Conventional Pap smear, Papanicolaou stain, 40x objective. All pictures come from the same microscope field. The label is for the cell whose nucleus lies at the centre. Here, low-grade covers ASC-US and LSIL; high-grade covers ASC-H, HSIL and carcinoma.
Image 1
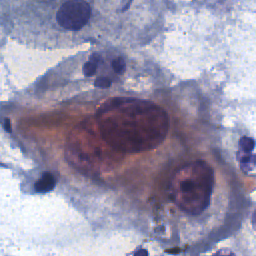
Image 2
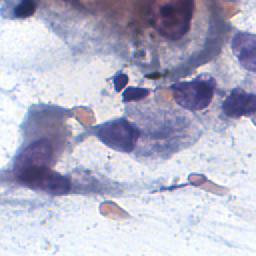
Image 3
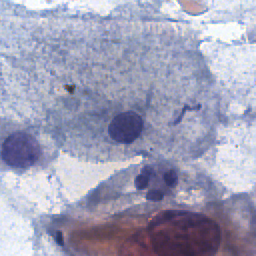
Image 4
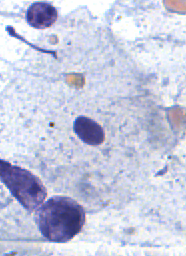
{"image_1": "low-grade", "image_2": "NILM", "image_3": "NILM", "image_4": "NILM"}